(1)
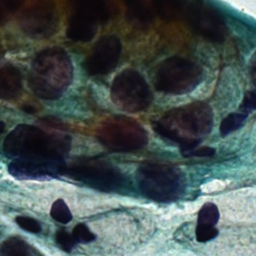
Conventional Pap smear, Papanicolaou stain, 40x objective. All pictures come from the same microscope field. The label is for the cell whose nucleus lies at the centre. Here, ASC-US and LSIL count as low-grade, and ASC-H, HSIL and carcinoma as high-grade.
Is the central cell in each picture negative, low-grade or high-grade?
Seen here: high-grade squamous abnormality (ASC-H, HSIL or carcinoma).
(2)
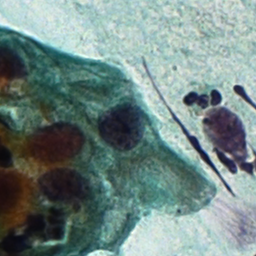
Seen here: low-grade (ASC-US or LSIL).